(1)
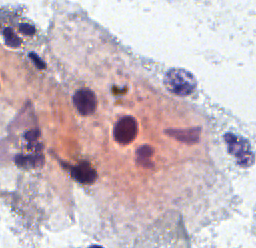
Pap test, conventional preparation, light microscopy.
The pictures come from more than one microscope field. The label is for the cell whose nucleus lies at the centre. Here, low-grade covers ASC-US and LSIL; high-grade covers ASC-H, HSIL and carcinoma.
Seen here: NILM.
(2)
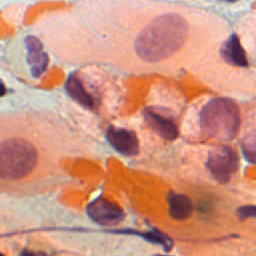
Read as NILM.
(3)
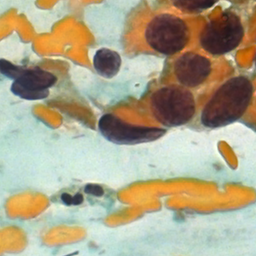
Read as high-grade squamous abnormality (ASC-H, HSIL or carcinoma).